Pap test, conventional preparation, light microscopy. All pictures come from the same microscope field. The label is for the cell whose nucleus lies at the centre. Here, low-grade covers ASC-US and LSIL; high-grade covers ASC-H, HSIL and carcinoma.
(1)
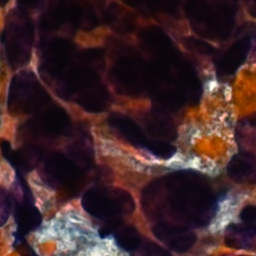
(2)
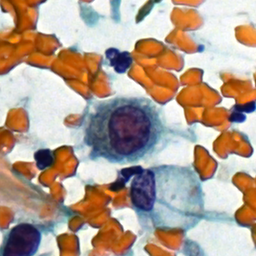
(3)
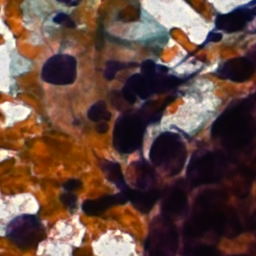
Image 1: high-grade
Image 2: high-grade
Image 3: high-grade